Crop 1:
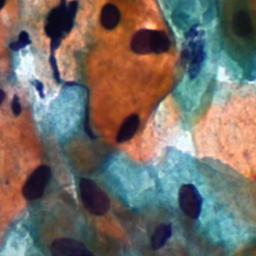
Cervical cytology (conventional smear), Papanicolaou stain.
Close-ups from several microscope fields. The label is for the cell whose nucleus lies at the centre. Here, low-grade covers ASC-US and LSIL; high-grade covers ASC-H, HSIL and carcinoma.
{"grade": "NILM"}
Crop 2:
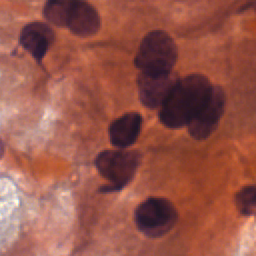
{"grade": "NILM"}
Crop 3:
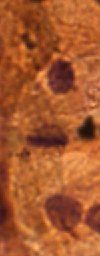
{"grade": "NILM"}
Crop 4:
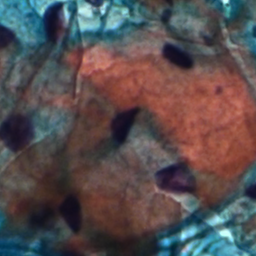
{"grade": "NILM"}
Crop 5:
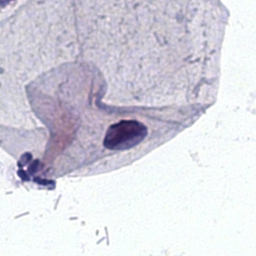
{"grade": "NILM"}